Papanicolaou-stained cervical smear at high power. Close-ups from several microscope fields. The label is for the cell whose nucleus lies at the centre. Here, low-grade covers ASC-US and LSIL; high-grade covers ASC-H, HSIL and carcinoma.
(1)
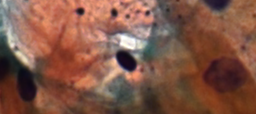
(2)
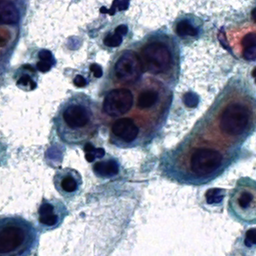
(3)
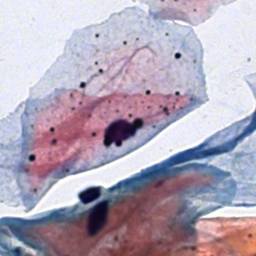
Image 1: NILM
Image 2: high-grade squamous abnormality (ASC-H, HSIL or carcinoma)
Image 3: NILM